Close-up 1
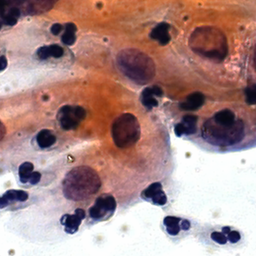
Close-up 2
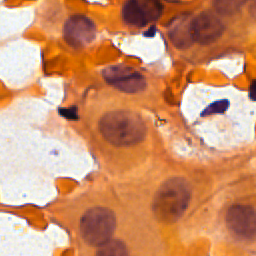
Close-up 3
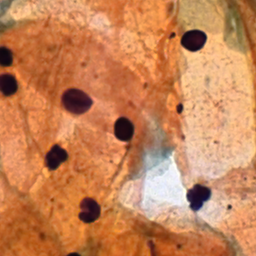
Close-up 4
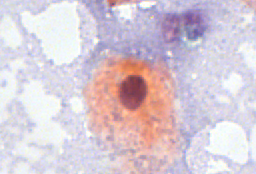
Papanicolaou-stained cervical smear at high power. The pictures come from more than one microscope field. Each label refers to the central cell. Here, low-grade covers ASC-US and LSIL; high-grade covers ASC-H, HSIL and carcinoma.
{"close-up_1": "NILM", "close-up_2": "NILM", "close-up_3": "NILM", "close-up_4": "NILM"}